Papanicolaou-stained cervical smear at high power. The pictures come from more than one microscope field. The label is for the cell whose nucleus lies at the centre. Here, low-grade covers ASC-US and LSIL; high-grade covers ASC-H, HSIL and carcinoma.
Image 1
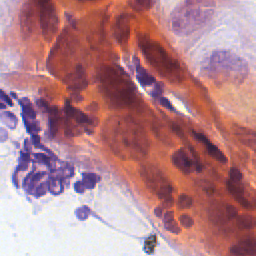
Interpretation: low-grade.
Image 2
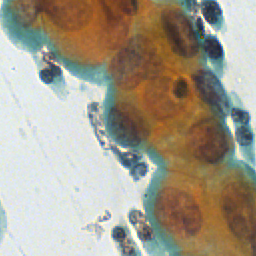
Interpretation: negative (NILM).
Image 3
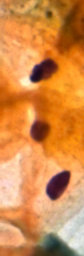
Seen here: negative (NILM).
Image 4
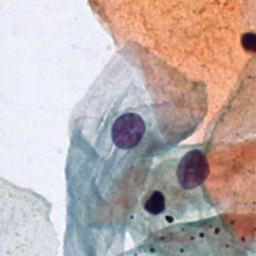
Interpretation: negative (NILM).
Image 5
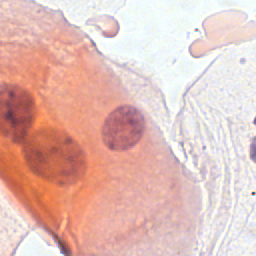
Seen here: low-grade.
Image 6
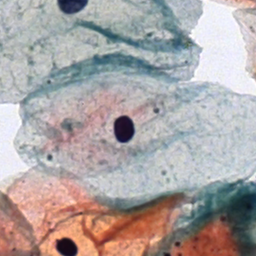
Read as negative (NILM).
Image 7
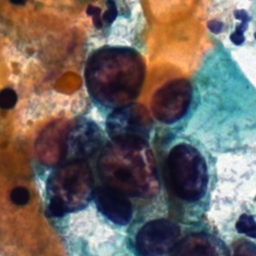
Classified as high-grade squamous abnormality (ASC-H, HSIL or carcinoma).
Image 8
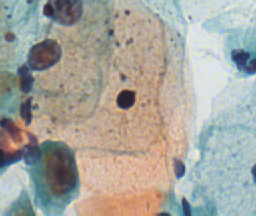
Negative (NILM).